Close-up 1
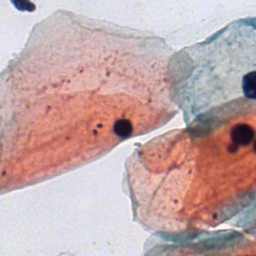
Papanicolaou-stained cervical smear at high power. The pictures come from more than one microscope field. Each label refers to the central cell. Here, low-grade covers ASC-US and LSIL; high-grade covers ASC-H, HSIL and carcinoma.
Interpretation: NILM.
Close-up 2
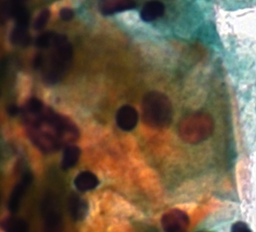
Read as NILM.
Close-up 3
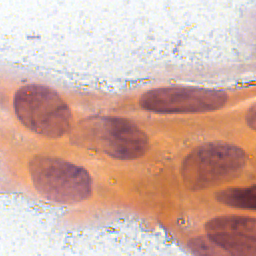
Low-grade.
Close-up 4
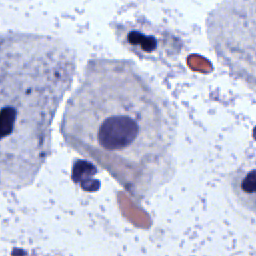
NILM.
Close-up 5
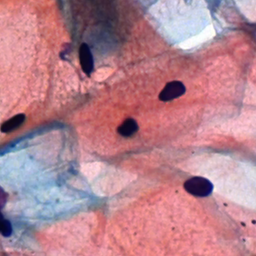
Classified as NILM.